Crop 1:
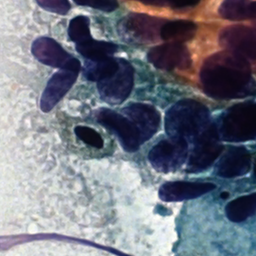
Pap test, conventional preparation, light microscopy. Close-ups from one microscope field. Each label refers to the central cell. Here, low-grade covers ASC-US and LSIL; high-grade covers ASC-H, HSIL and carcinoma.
High-grade range, ASC-H to squamous cell carcinoma.
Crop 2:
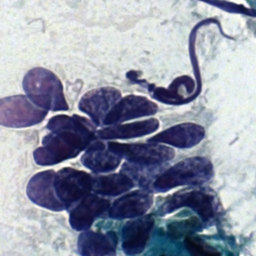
Classified as high-grade range, ASC-H to squamous cell carcinoma.
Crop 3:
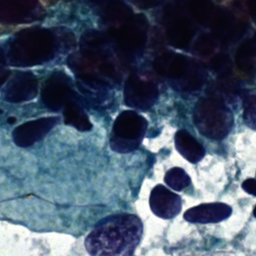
Classified as high-grade range, ASC-H to squamous cell carcinoma.
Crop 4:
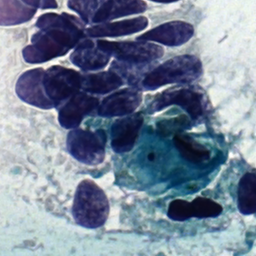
Interpretation: high-grade range, ASC-H to squamous cell carcinoma.
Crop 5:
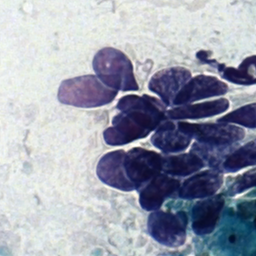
Seen here: high-grade range, ASC-H to squamous cell carcinoma.
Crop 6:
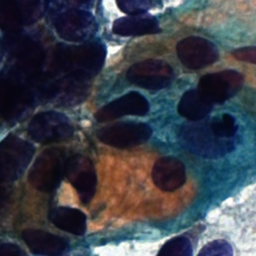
Seen here: high-grade range, ASC-H to squamous cell carcinoma.